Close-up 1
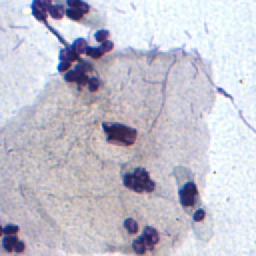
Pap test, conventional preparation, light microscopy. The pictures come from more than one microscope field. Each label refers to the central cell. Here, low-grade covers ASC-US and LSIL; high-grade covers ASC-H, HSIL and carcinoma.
Grade: negative (NILM)
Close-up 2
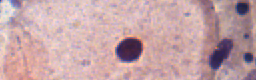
Grade: negative (NILM)
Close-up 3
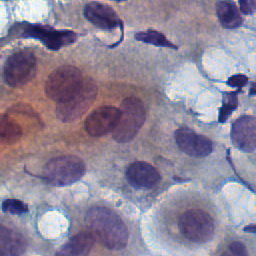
Grade: negative (NILM)
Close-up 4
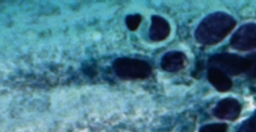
Grade: high-grade
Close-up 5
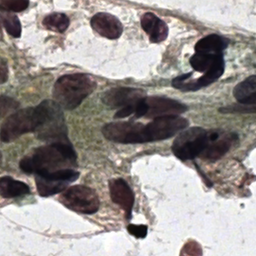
Grade: high-grade